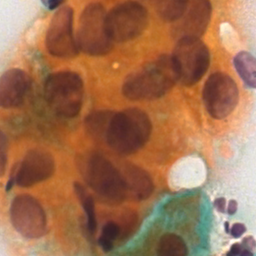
Pap test, conventional preparation, light microscopy.
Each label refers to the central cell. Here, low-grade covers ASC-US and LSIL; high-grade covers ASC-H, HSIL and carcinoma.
High-grade squamous abnormality (ASC-H, HSIL or carcinoma).